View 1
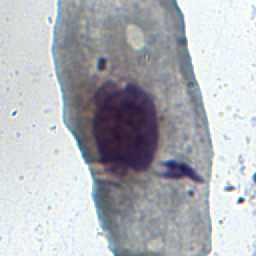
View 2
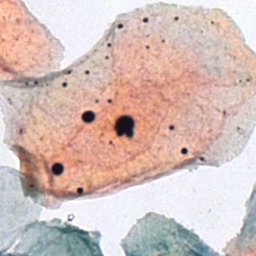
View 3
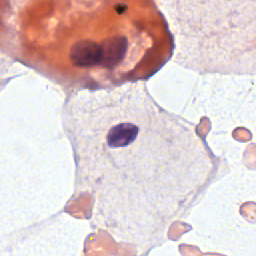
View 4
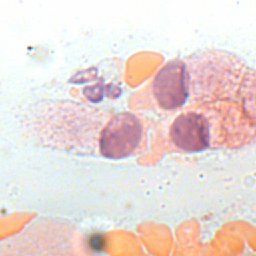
Papanicolaou-stained cervical smear at high power.
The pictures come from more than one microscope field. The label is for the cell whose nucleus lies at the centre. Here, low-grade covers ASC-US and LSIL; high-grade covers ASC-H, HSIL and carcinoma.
View 1: low-grade (ASC-US or LSIL)
View 2: NILM
View 3: NILM
View 4: NILM